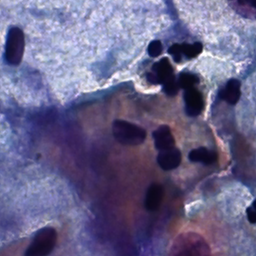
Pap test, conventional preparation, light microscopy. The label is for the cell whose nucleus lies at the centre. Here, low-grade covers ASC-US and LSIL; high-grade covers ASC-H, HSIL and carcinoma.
Read as negative for intraepithelial lesion or malignancy (NILM).